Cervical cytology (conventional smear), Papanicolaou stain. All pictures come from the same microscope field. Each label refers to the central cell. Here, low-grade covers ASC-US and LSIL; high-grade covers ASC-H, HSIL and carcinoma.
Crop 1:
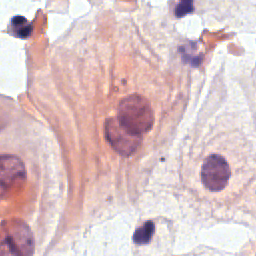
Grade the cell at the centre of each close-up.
Read as atypical or low-grade squamous change (ASC-US or LSIL).
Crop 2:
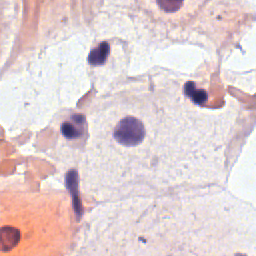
Classified as NILM.
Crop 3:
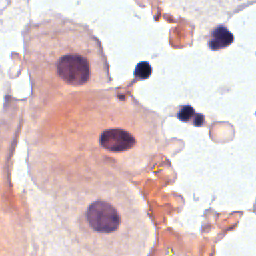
Classified as NILM.
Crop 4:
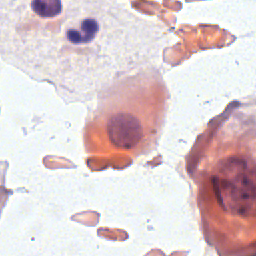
Read as NILM.
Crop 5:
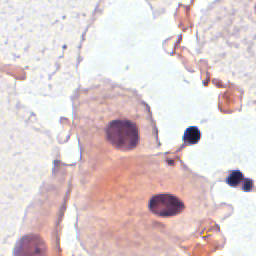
Read as NILM.
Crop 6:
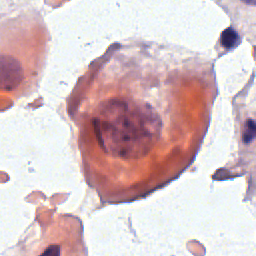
Atypical or low-grade squamous change (ASC-US or LSIL).
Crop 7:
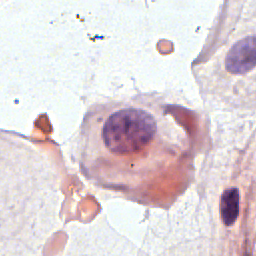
Seen here: atypical or low-grade squamous change (ASC-US or LSIL).
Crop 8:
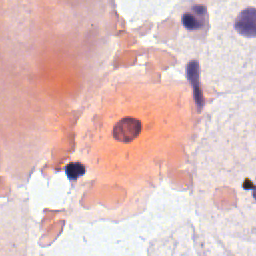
Classified as NILM.